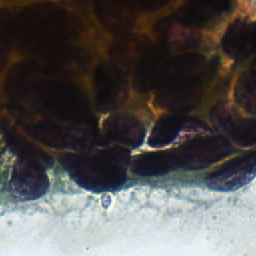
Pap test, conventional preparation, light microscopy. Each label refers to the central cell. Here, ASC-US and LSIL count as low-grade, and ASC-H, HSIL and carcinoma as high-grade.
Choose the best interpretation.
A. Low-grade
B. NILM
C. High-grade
C. High-grade